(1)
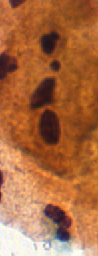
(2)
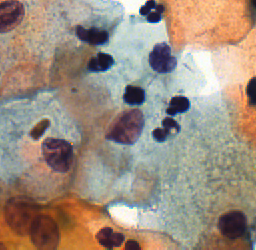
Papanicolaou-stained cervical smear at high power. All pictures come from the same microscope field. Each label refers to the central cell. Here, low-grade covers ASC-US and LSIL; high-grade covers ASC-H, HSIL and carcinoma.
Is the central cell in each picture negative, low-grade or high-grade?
Image 1: negative (NILM)
Image 2: negative (NILM)